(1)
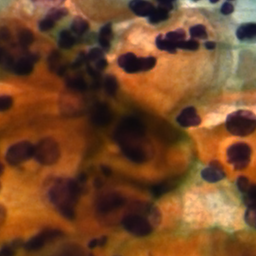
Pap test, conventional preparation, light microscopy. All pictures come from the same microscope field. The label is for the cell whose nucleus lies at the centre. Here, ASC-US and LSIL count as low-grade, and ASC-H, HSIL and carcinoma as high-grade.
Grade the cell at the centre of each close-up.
NILM.
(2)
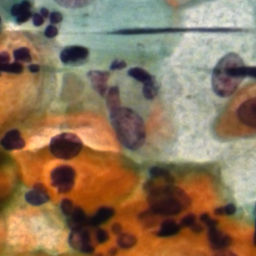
Read as NILM.
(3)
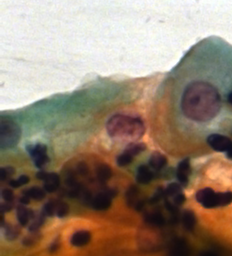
Seen here: NILM.
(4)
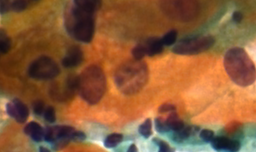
NILM.
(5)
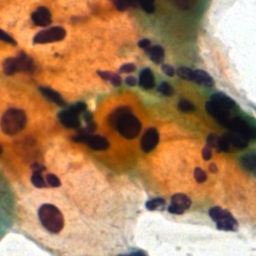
Interpretation: NILM.
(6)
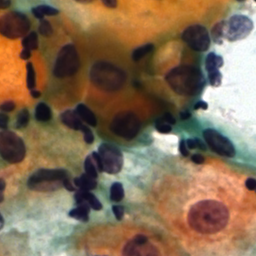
Interpretation: NILM.